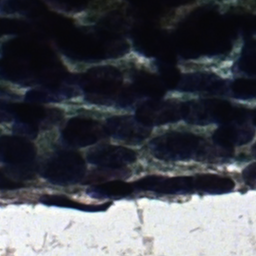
Cervical cytology (conventional smear), Papanicolaou stain.
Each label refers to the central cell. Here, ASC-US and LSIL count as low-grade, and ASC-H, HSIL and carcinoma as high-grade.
{"grade": "high-grade"}